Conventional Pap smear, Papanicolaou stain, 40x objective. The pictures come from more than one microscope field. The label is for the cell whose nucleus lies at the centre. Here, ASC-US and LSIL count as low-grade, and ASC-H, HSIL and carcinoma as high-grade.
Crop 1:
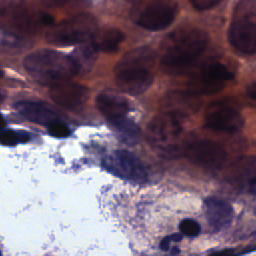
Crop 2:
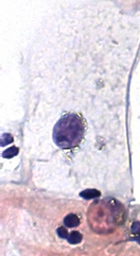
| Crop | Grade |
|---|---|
| 1 | high-grade (ASC-H or worse) |
| 2 | negative (NILM) |